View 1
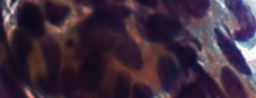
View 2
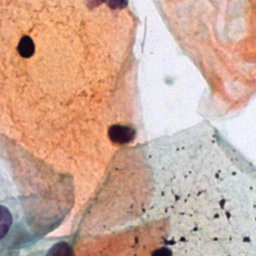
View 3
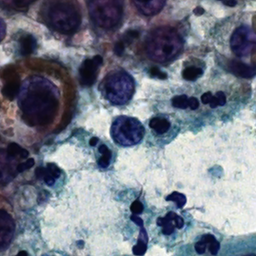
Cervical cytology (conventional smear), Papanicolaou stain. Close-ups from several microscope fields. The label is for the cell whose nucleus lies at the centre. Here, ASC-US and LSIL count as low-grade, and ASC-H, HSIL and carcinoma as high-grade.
View 1: high-grade range, ASC-H to squamous cell carcinoma
View 2: negative for intraepithelial lesion or malignancy (NILM)
View 3: high-grade range, ASC-H to squamous cell carcinoma